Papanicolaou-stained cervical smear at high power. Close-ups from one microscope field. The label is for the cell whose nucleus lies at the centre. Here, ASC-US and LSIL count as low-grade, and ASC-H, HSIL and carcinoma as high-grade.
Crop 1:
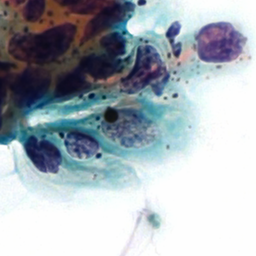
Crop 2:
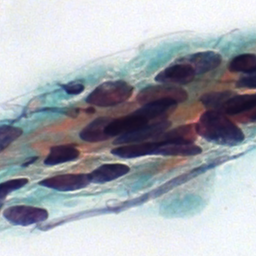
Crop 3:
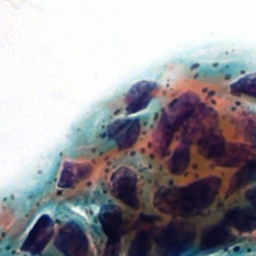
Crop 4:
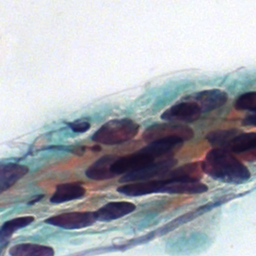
Crop 1: high-grade (ASC-H or worse)
Crop 2: high-grade (ASC-H or worse)
Crop 3: high-grade (ASC-H or worse)
Crop 4: high-grade (ASC-H or worse)